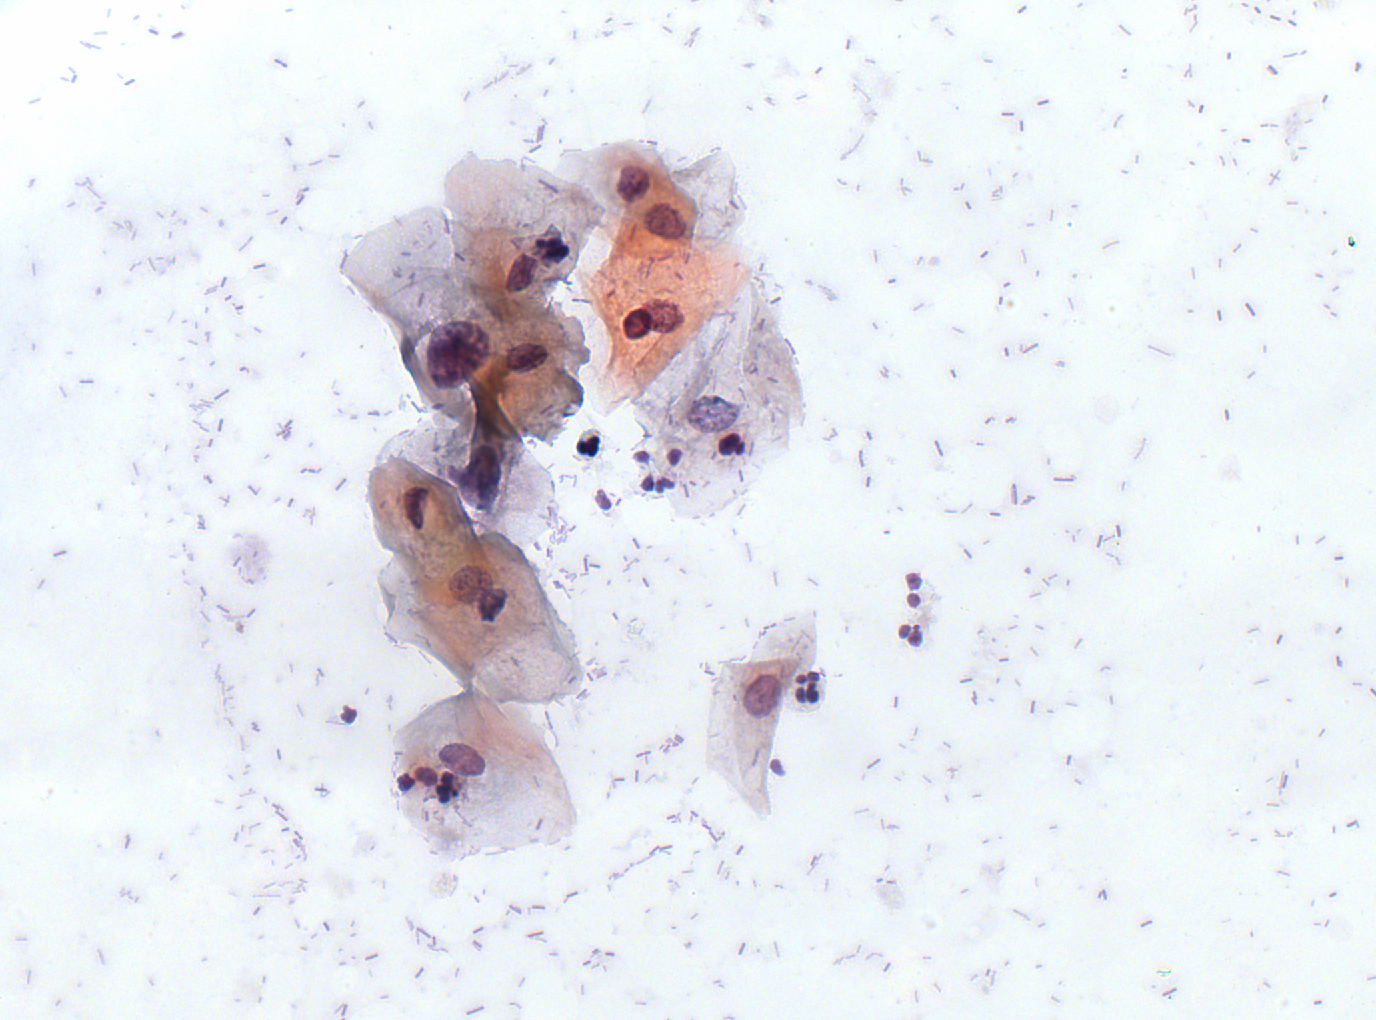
Conventional Pap smear, Papanicolaou stain, 40x objective.
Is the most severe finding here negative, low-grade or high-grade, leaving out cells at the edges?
Low-grade (ASC-US or LSIL).
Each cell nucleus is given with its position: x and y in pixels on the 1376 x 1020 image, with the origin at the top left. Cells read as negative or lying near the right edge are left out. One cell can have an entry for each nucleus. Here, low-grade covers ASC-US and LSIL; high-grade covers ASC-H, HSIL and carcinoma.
Low-grade at x=634, y=183
Low-grade at x=664, y=222
Low-grade at x=665, y=313
Low-grade at x=453, y=358
Low-grade at x=714, y=414
Low-grade at x=482, y=483
Low-grade at x=413, y=505